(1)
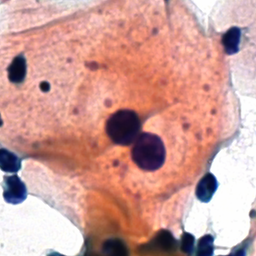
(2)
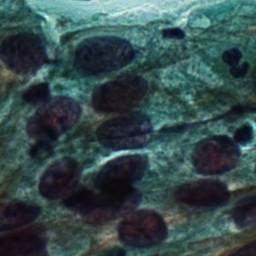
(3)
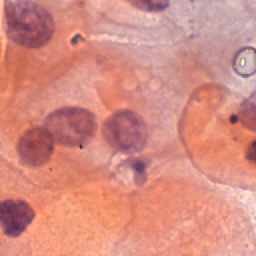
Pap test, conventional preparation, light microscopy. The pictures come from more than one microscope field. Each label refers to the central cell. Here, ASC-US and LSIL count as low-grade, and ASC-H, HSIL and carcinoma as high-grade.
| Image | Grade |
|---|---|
| 1 | low-grade |
| 2 | high-grade squamous abnormality (ASC-H, HSIL or carcinoma) |
| 3 | low-grade |